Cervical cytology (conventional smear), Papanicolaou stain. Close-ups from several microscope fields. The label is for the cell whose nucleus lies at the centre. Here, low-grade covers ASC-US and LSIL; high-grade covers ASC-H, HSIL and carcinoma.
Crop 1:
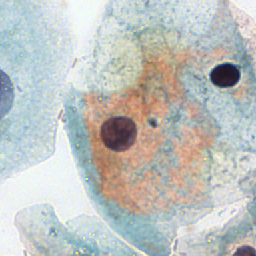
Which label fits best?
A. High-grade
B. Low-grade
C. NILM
C. NILM
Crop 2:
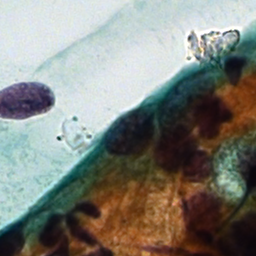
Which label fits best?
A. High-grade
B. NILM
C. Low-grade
A. High-grade